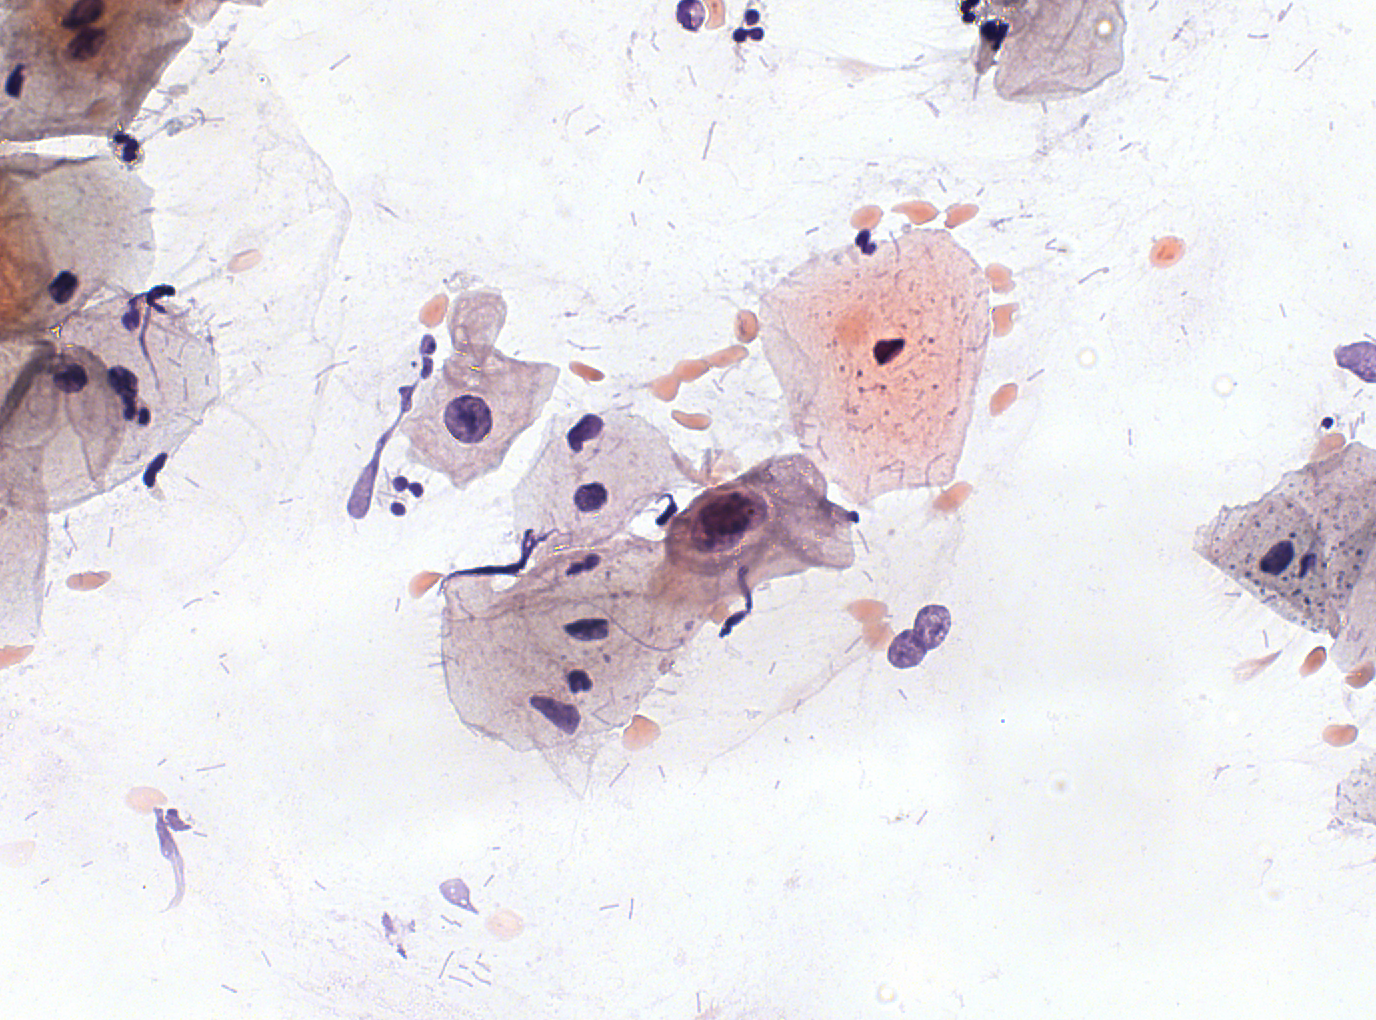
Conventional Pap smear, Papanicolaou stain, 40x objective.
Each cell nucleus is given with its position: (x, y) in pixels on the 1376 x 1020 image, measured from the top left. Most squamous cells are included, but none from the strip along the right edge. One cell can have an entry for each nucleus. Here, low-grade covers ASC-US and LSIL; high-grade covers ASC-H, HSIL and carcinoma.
1. NILM: (88, 9)
2. NILM: (87, 35)
3. NILM: (63, 284)
4. NILM: (889, 350)
5. NILM: (73, 367)
6. NILM: (127, 384)
7. Low-grade: (474, 422)
8. NILM: (590, 427)
9. NILM: (592, 490)
10. Low-grade: (742, 509)
11. Low-grade: (722, 536)
12. NILM: (587, 625)
13. NILM: (568, 712)
Most severe finding listed: low-grade range, ASC-US to LSIL.